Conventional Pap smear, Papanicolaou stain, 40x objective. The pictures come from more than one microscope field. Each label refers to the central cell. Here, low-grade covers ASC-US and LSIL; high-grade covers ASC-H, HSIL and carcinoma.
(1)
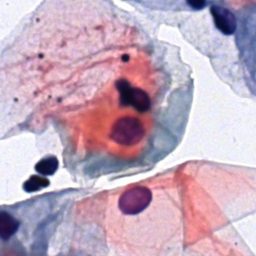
Read as NILM.
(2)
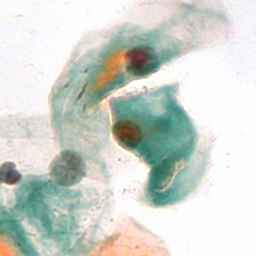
Read as NILM.
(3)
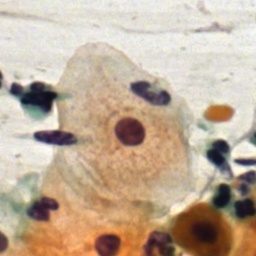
Seen here: NILM.
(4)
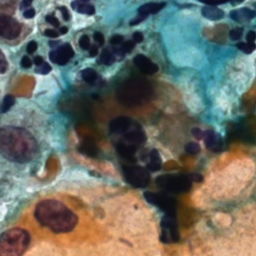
Seen here: NILM.
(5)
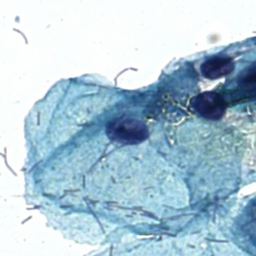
Interpretation: NILM.